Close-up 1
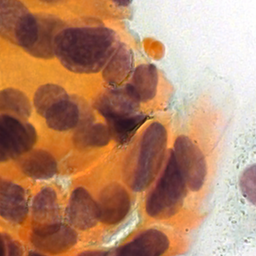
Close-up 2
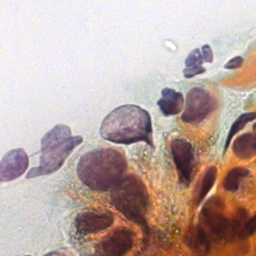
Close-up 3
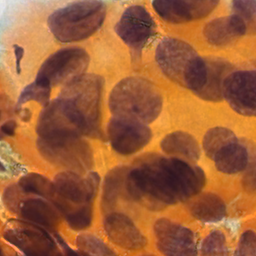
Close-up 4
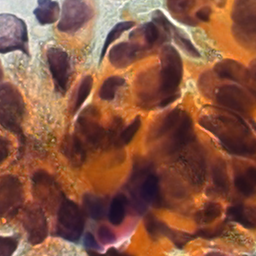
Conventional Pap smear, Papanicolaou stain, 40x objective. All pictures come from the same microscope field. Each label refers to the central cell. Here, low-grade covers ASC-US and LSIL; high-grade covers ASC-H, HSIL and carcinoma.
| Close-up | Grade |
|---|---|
| 1 | high-grade |
| 2 | high-grade |
| 3 | high-grade |
| 4 | high-grade |